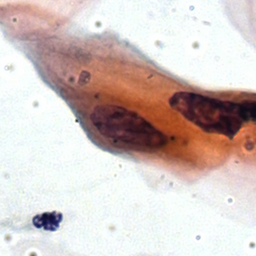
Cervical cytology (conventional smear), Papanicolaou stain.
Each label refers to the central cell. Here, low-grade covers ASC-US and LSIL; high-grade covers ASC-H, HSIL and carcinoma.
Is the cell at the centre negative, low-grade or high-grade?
Seen here: low-grade.